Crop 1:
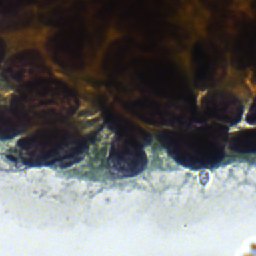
Papanicolaou-stained cervical smear at high power.
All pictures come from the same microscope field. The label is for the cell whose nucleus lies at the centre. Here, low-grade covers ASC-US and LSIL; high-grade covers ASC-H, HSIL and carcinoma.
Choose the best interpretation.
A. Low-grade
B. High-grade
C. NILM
B. High-grade
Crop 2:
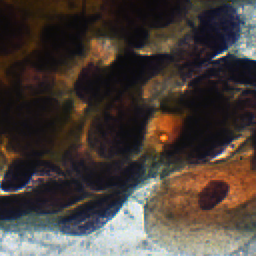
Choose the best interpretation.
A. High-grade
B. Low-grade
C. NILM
A. High-grade